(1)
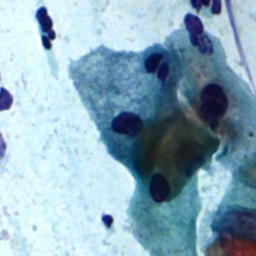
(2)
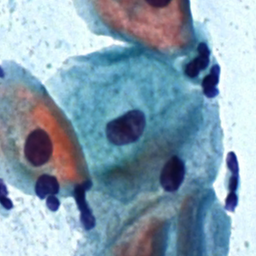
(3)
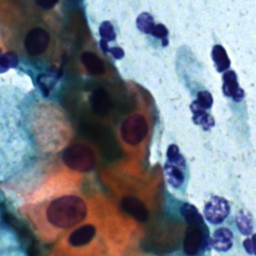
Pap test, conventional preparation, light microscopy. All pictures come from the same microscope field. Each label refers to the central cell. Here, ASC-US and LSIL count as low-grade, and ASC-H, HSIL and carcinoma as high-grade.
Image 1: NILM
Image 2: NILM
Image 3: NILM